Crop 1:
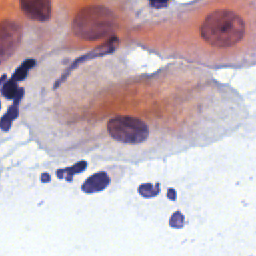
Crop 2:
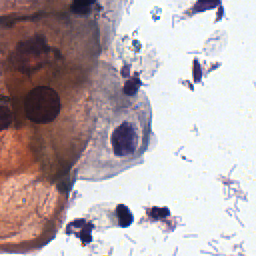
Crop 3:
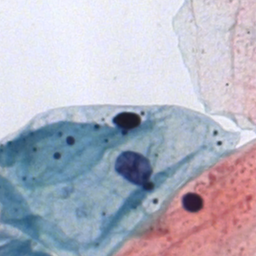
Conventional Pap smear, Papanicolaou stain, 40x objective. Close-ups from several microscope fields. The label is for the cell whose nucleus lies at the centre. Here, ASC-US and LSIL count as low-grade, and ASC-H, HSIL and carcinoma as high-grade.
Crop 1: negative (NILM)
Crop 2: low-grade
Crop 3: negative (NILM)